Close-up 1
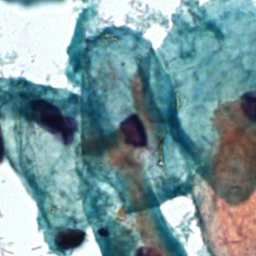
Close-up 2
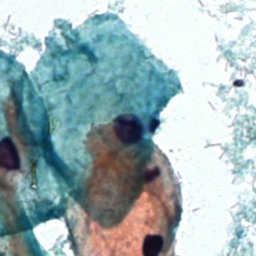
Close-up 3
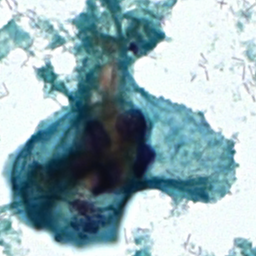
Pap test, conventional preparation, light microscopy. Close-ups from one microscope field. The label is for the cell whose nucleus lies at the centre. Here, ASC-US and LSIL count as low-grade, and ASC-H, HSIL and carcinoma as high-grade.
Close-up 1: NILM
Close-up 2: NILM
Close-up 3: NILM